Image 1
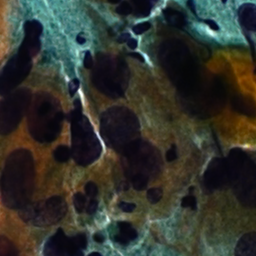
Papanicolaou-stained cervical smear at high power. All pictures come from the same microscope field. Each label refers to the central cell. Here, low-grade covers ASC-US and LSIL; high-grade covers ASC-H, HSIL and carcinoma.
Read as high-grade (ASC-H or worse).
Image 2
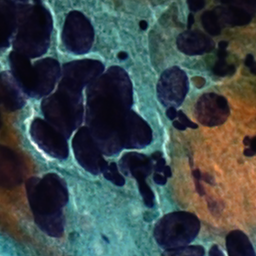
Classified as high-grade (ASC-H or worse).
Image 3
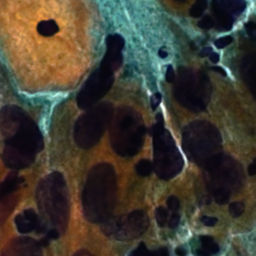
Read as high-grade (ASC-H or worse).